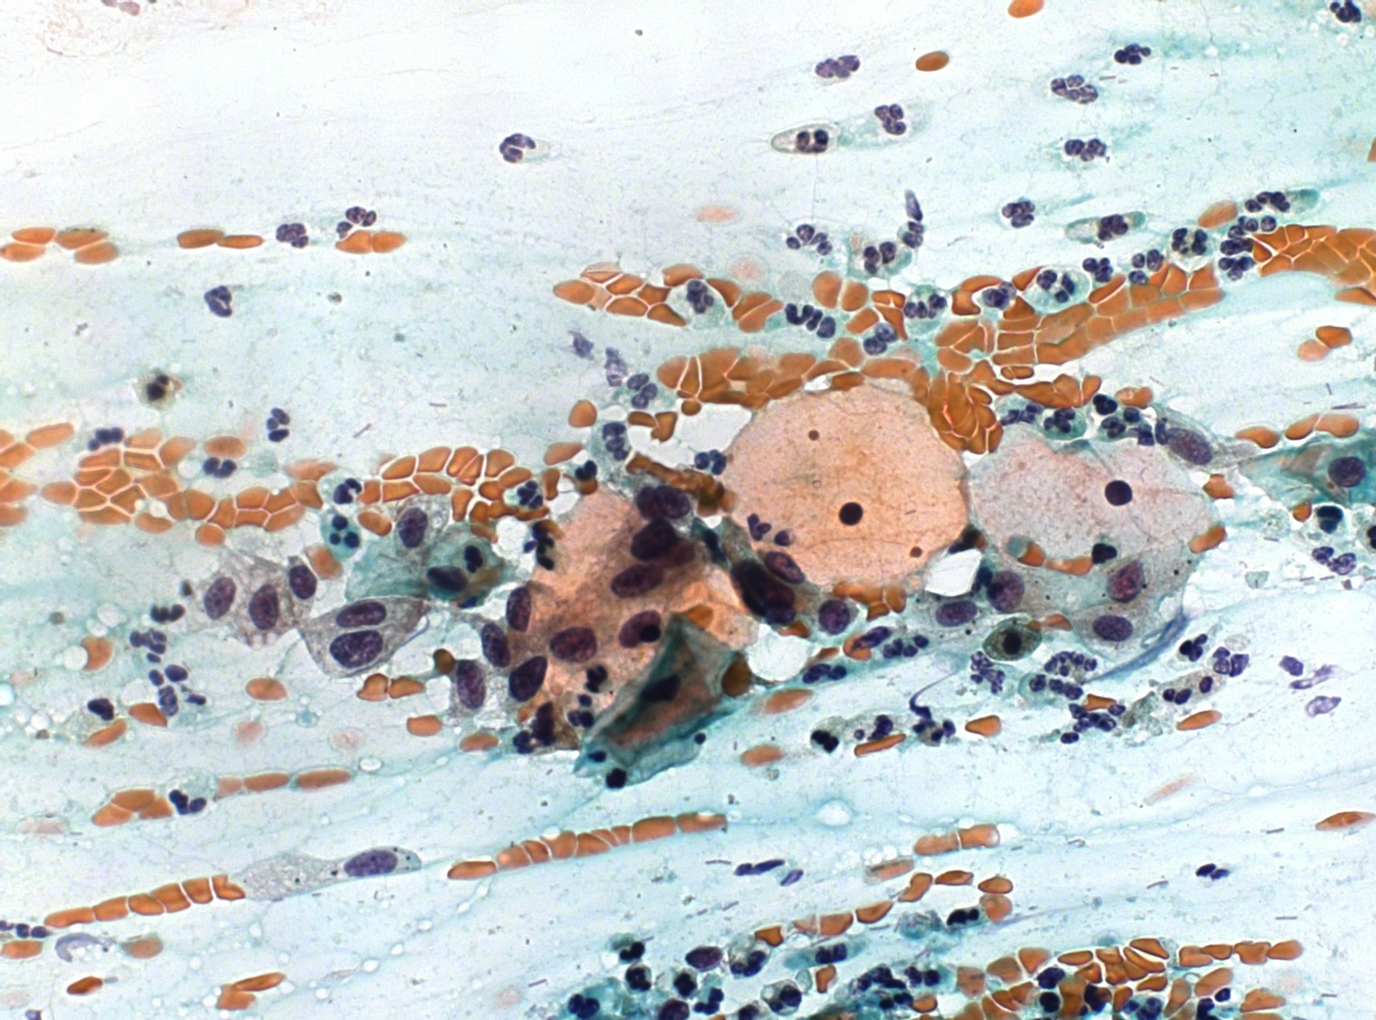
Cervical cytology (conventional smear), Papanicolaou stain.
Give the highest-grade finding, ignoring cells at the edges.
High-grade (ASC-H or worse).
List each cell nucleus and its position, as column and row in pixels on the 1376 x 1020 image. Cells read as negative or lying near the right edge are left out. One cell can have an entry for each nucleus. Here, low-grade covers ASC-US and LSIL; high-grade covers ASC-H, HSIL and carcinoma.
High-grade (ASC-H or worse): column 1187, row 439; column 677, row 502; column 652, row 507; column 413, row 530; column 654, row 535; column 782, row 562; column 637, row 573; column 309, row 582; column 760, row 592; column 219, row 597; column 524, row 600; column 257, row 605; column 363, row 614; column 640, row 624; column 502, row 639; column 368, row 642; column 577, row 642; column 529, row 672; column 475, row 680
Low-grade range, ASC-US to LSIL: column 1124, row 582; column 1006, row 590; column 373, row 863